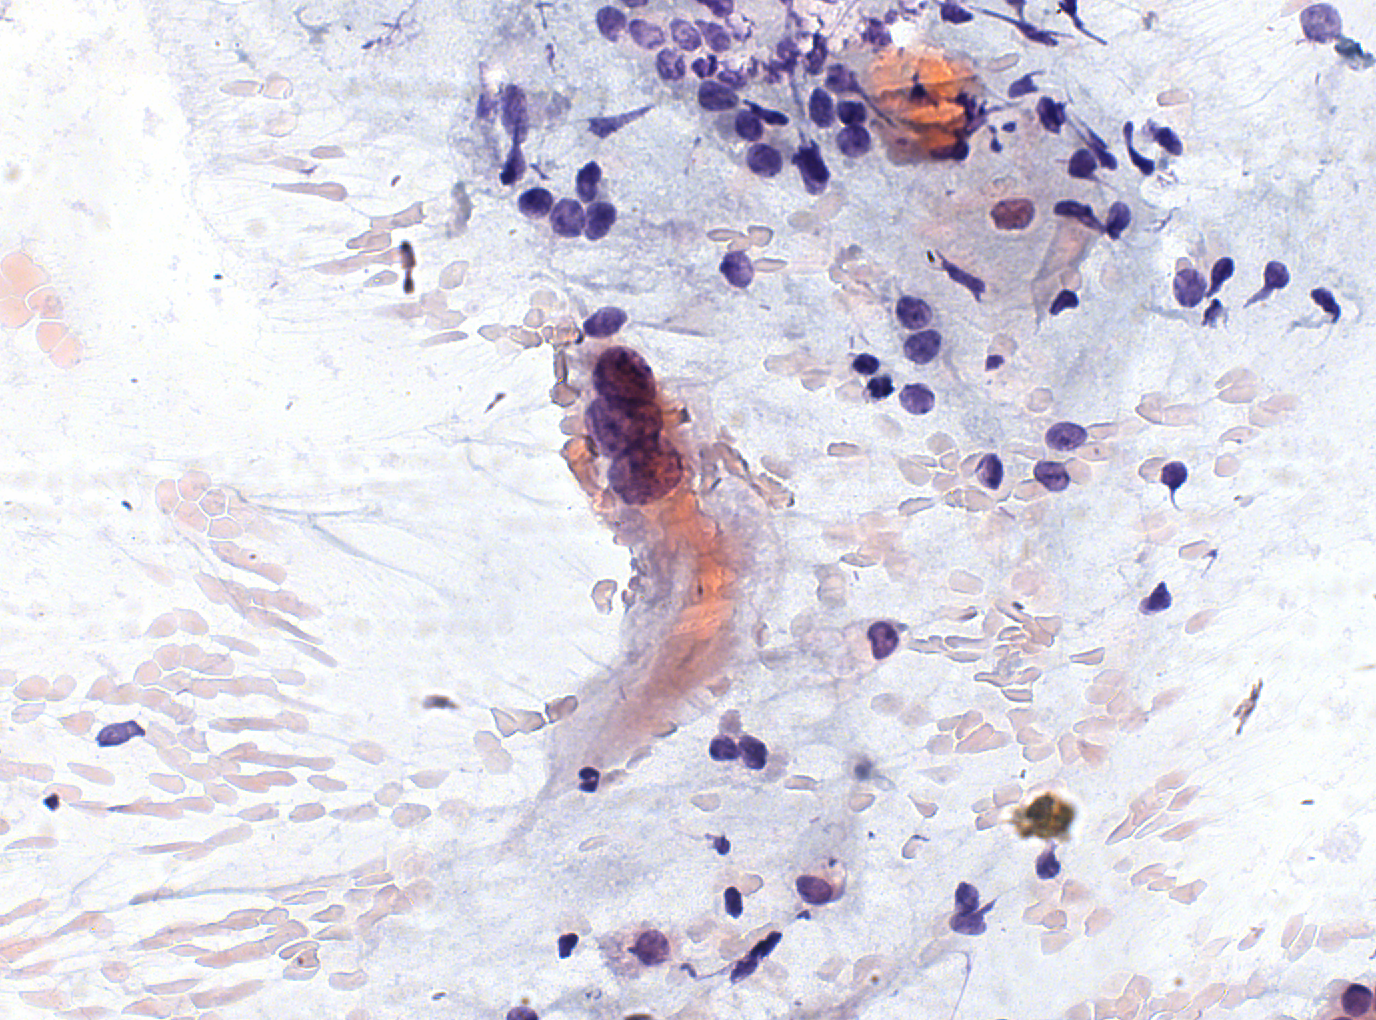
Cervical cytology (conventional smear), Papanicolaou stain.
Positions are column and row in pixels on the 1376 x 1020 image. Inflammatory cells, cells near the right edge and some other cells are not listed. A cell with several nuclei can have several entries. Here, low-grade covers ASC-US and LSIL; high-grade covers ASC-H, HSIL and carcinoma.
1. NILM: column 618, row 18
2. NILM: column 714, row 33
3. NILM: column 647, row 34
4. NILM: column 694, row 34
5. NILM: column 679, row 62
6. NILM: column 720, row 99
7. NILM: column 827, row 114
8. NILM: column 753, row 135
9. NILM: column 860, row 138
10. NILM: column 764, row 162
11. NILM: column 542, row 198
12. NILM: column 1013, row 204
13. NILM: column 557, row 212
14. NILM: column 603, row 215
15. NILM: column 918, row 315
16. NILM: column 925, row 335
17. Low-grade: column 625, row 373
18. Low-grade: column 624, row 423
19. Low-grade: column 644, row 466
20. NILM: column 879, row 645
21. NILM: column 754, row 744
22. NILM: column 820, row 889
23. NILM: column 647, row 949
Listed nuclei by grade: 20 NILM and 3 low-grade.
Highest grade among these cells: low-grade range, ASC-US to LSIL.